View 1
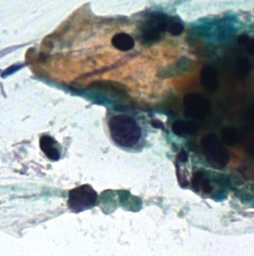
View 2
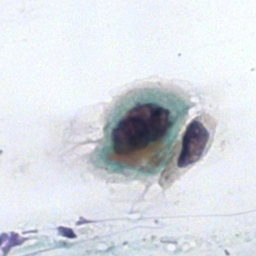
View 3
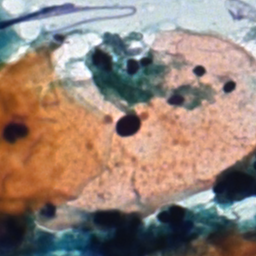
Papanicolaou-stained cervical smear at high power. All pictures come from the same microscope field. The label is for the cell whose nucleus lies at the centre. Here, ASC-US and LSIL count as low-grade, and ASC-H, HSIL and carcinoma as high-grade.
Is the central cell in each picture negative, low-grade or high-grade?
View 1: negative (NILM)
View 2: high-grade range, ASC-H to squamous cell carcinoma
View 3: negative (NILM)